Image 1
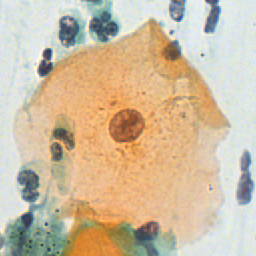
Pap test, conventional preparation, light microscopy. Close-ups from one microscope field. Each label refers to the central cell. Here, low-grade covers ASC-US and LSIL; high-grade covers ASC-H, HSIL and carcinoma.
{"grade": "NILM"}
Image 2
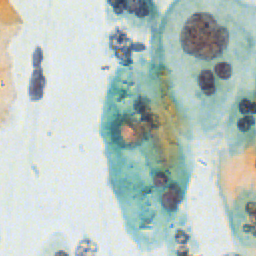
{"grade": "NILM"}
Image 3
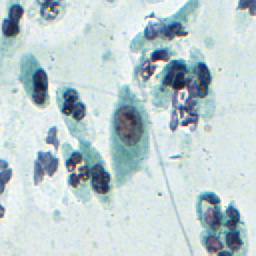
{"grade": "NILM"}
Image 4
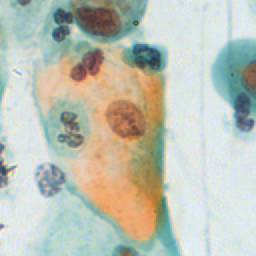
{"grade": "NILM"}